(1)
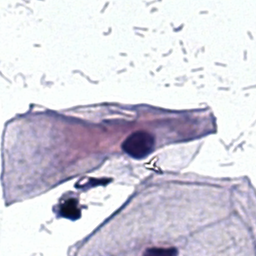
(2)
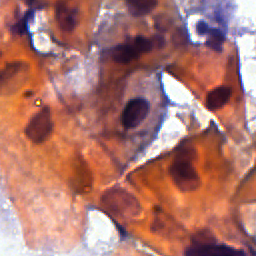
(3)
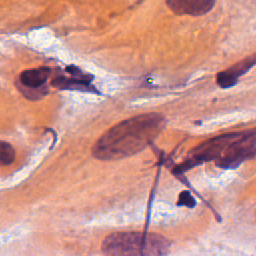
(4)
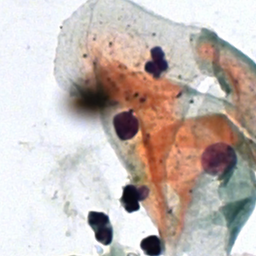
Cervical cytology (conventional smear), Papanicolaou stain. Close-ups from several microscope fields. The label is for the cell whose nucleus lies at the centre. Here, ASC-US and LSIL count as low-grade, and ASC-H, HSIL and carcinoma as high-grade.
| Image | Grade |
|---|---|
| 1 | negative for intraepithelial lesion or malignancy (NILM) |
| 2 | negative for intraepithelial lesion or malignancy (NILM) |
| 3 | low-grade range, ASC-US to LSIL |
| 4 | negative for intraepithelial lesion or malignancy (NILM) |